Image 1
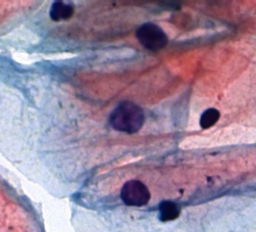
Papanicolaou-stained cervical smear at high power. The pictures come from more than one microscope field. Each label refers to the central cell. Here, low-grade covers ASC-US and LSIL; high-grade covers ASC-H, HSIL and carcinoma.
Seen here: NILM.
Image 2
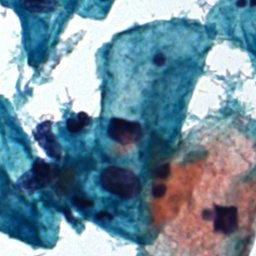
NILM.
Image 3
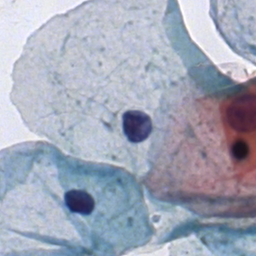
Seen here: NILM.
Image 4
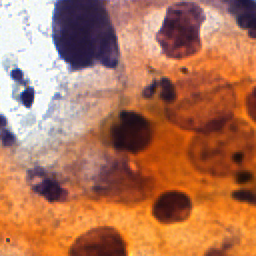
Read as low-grade.
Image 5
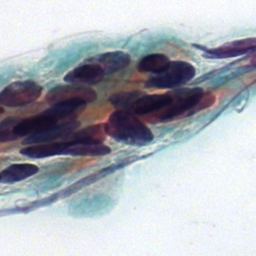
High-grade.